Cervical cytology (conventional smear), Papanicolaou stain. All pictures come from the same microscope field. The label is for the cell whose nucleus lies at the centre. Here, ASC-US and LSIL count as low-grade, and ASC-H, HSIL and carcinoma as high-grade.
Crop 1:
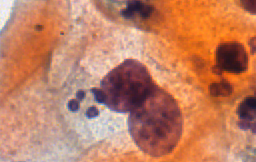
{"grade": "low-grade"}
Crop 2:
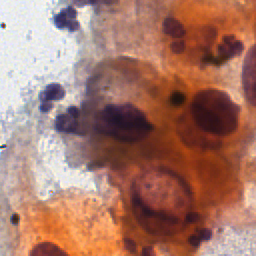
{"grade": "low-grade"}
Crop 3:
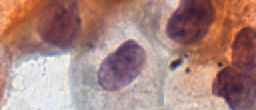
{"grade": "low-grade"}
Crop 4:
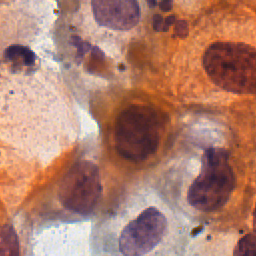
{"grade": "low-grade"}